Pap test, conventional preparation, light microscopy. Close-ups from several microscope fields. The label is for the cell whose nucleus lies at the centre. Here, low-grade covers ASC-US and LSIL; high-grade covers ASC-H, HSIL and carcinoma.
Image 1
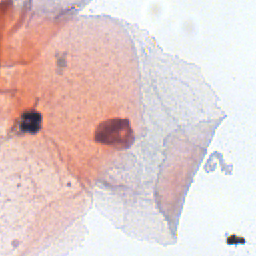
Interpretation: negative for intraepithelial lesion or malignancy (NILM).
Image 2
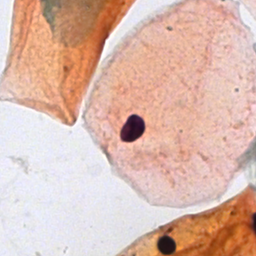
Seen here: negative for intraepithelial lesion or malignancy (NILM).
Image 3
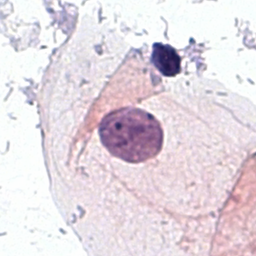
Seen here: low-grade.